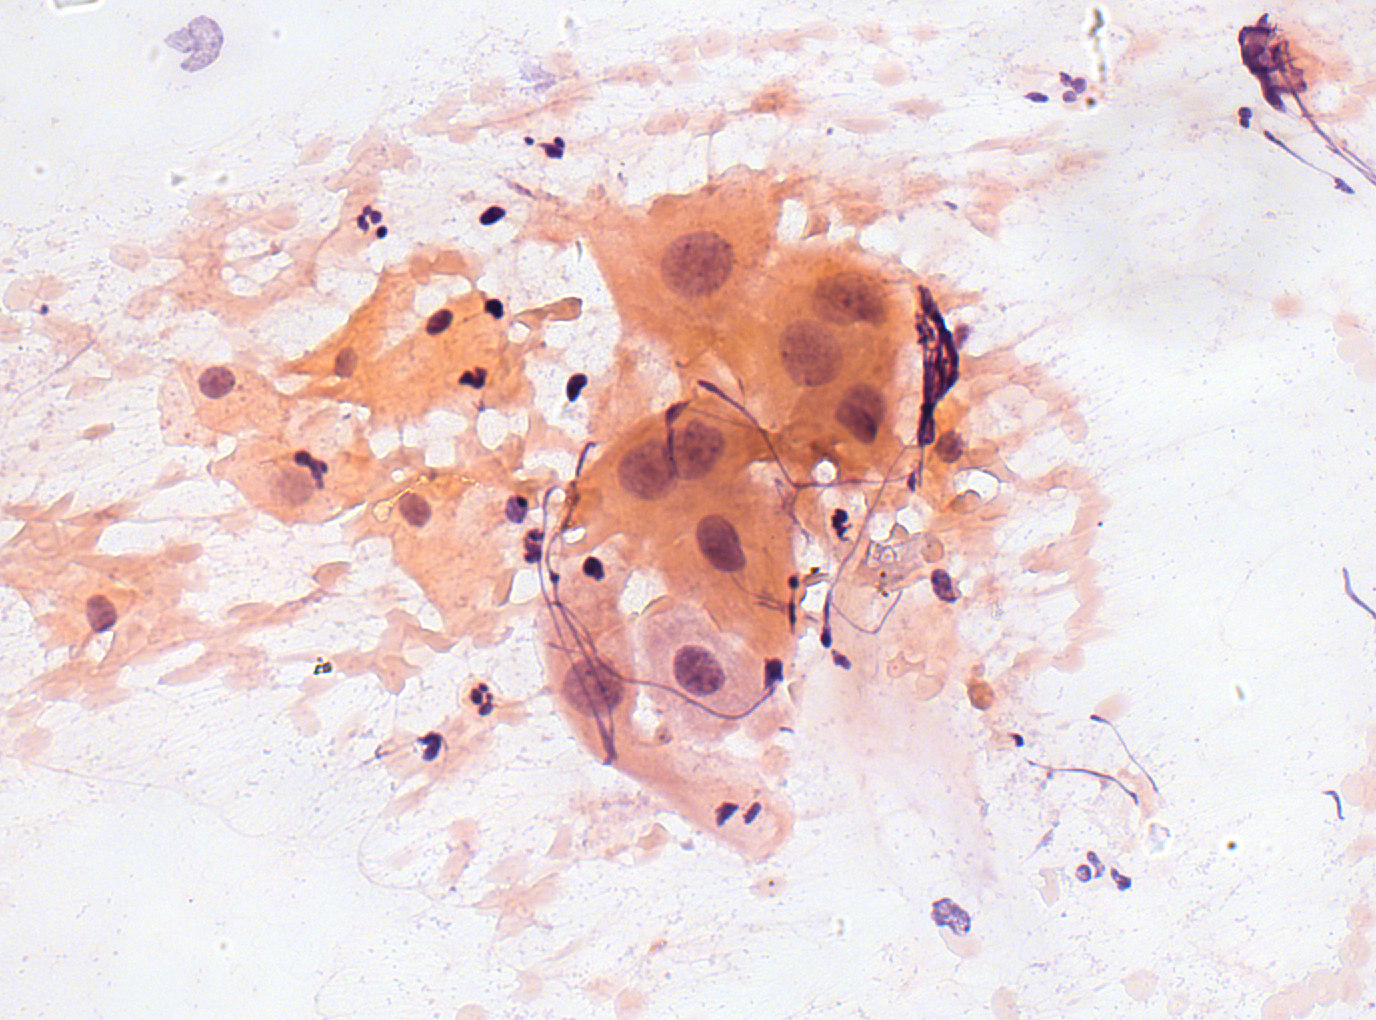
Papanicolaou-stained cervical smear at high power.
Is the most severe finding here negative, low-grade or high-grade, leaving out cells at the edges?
Low-grade range, ASC-US to LSIL.
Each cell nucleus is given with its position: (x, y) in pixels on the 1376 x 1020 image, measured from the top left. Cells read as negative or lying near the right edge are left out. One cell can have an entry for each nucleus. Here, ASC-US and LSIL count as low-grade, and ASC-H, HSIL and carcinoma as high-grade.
Low-grade at (695, 255)
Low-grade at (849, 302)
Low-grade at (809, 350)
Low-grade at (855, 408)
Low-grade at (696, 446)
Low-grade at (648, 474)
Low-grade at (722, 542)
Low-grade at (700, 667)
Low-grade at (592, 682)